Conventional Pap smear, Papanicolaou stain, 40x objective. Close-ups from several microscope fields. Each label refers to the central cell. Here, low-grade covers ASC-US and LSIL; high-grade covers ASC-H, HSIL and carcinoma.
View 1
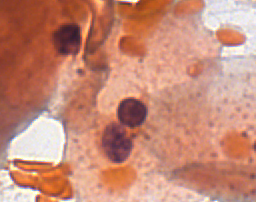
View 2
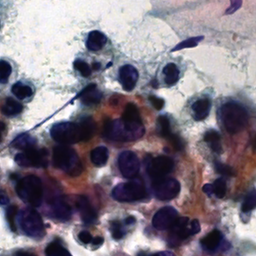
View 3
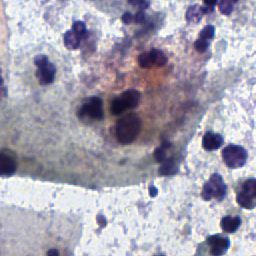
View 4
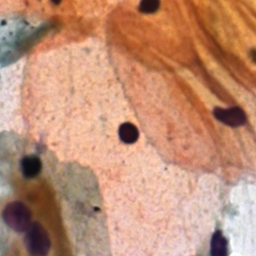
View 1: NILM
View 2: high-grade (ASC-H or worse)
View 3: NILM
View 4: NILM